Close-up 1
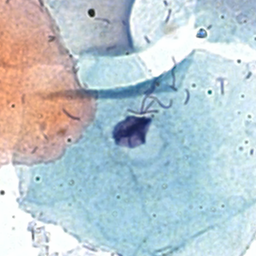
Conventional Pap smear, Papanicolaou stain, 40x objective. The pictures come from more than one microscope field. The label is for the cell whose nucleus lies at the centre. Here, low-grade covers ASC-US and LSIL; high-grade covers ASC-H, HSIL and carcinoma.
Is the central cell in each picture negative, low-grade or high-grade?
Classified as NILM.
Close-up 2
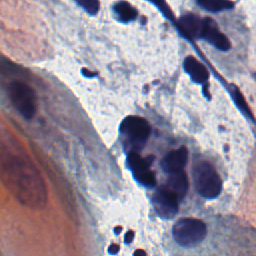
NILM.